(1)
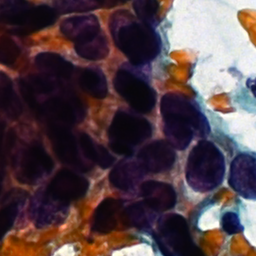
Cervical cytology (conventional smear), Papanicolaou stain.
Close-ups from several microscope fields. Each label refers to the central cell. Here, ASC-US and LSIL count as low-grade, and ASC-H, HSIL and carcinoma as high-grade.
{"grade": "high-grade"}
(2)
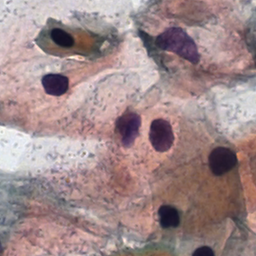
{"grade": "NILM"}
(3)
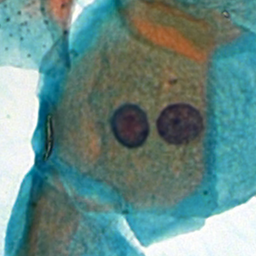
{"grade": "low-grade"}
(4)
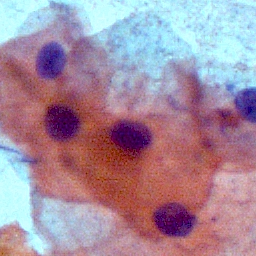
{"grade": "NILM"}